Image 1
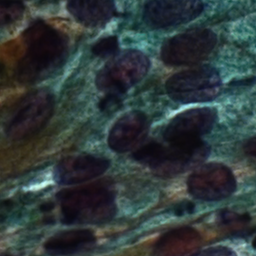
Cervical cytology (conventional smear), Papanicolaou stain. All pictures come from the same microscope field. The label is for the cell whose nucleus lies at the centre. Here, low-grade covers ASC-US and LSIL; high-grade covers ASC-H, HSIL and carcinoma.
Interpretation: high-grade range, ASC-H to squamous cell carcinoma.
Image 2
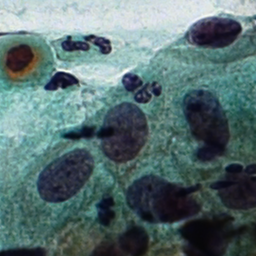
Read as high-grade range, ASC-H to squamous cell carcinoma.
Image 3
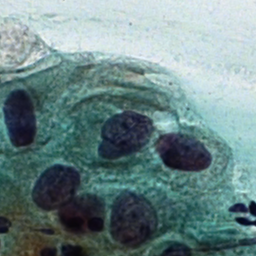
High-grade range, ASC-H to squamous cell carcinoma.